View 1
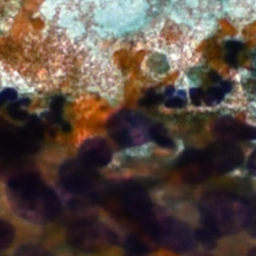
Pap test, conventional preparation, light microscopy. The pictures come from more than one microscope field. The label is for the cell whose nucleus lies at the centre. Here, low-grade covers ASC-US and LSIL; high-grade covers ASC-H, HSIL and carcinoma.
Read as high-grade.
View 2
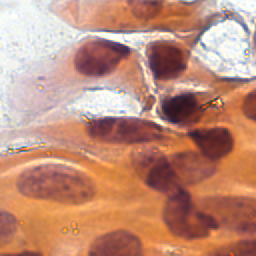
Low-grade range, ASC-US to LSIL.
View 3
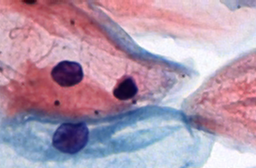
Read as NILM.
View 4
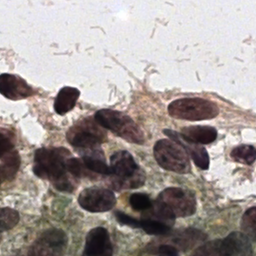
Interpretation: high-grade.
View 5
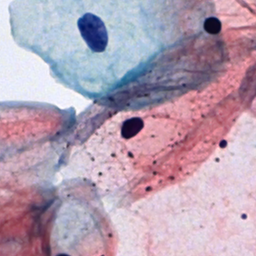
NILM.